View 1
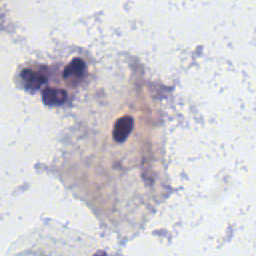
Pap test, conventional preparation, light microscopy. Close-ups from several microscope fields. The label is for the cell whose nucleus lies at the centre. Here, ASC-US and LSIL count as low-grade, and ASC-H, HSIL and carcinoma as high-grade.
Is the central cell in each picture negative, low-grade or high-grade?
Seen here: NILM.
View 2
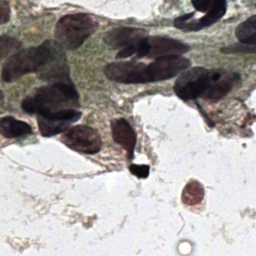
Interpretation: high-grade (ASC-H or worse).
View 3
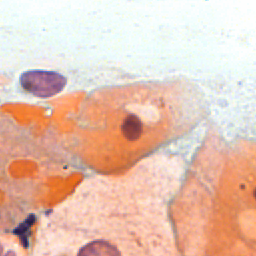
Read as NILM.
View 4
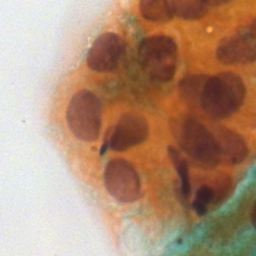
High-grade (ASC-H or worse).
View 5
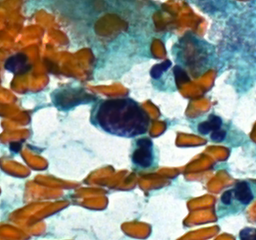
Interpretation: high-grade (ASC-H or worse).
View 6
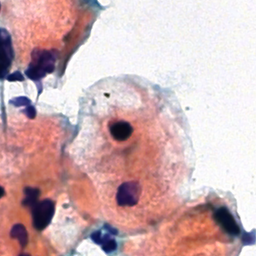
Seen here: NILM.